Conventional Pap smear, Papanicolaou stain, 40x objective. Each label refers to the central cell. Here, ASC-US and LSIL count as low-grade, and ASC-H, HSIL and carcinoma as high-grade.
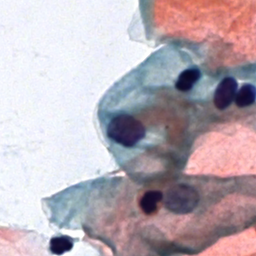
Grade: NILM